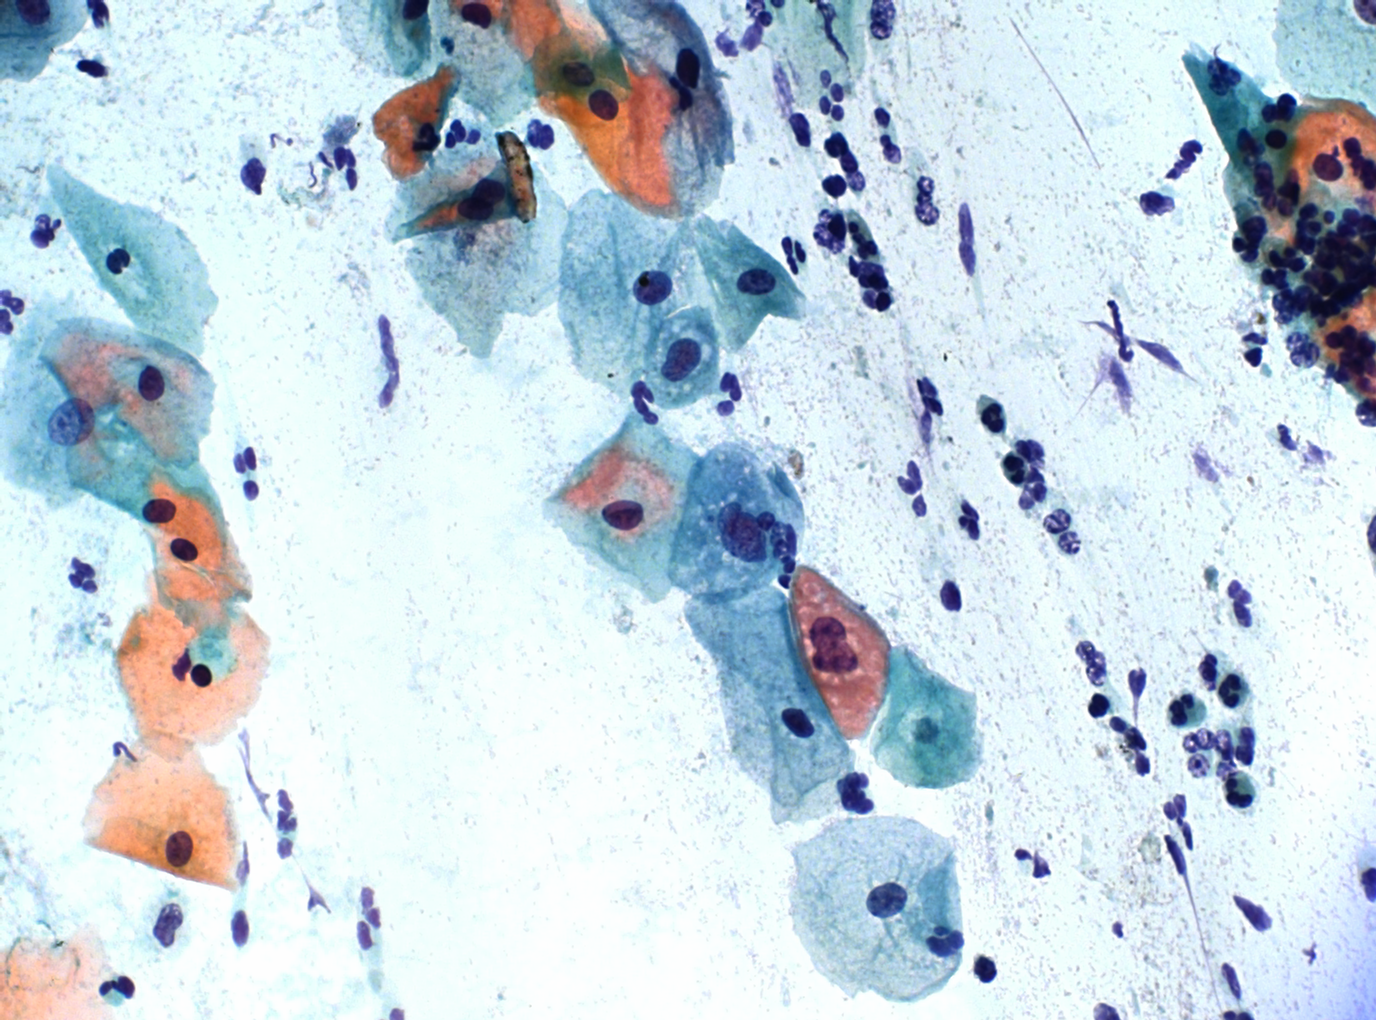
Pap test, conventional preparation, light microscopy.
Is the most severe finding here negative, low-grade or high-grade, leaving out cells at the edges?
Low-grade (ASC-US or LSIL).
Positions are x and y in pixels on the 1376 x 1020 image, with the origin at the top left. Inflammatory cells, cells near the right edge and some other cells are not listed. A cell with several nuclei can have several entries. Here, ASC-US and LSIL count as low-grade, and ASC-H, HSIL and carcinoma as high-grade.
- x=476, y=12: NILM
- x=578, y=67: NILM
- x=687, y=67: NILM
- x=600, y=100: NILM
- x=495, y=191: NILM
- x=478, y=210: NILM
- x=117, y=258: NILM
- x=755, y=279: NILM
- x=652, y=283: NILM
- x=679, y=362: NILM
- x=156, y=374: NILM
- x=73, y=421: NILM
- x=160, y=510: NILM
- x=626, y=513: NILM
- x=742, y=530: low-grade
- x=183, y=550: NILM
- x=825, y=629: low-grade
- x=840, y=657: low-grade
- x=202, y=678: NILM
- x=796, y=725: NILM
- x=182, y=845: NILM
- x=883, y=903: NILM
Listed nuclei by grade: 19 NILM and 3 low-grade.